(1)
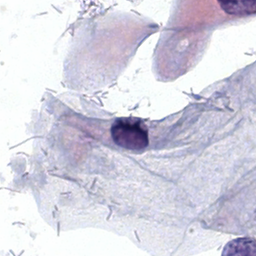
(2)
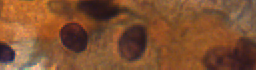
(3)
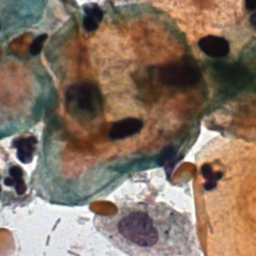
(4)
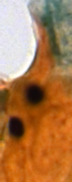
Cervical cytology (conventional smear), Papanicolaou stain.
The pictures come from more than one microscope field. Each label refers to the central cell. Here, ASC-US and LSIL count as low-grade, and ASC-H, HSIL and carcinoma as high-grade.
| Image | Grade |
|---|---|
| 1 | negative (NILM) |
| 2 | negative (NILM) |
| 3 | negative (NILM) |
| 4 | negative (NILM) |